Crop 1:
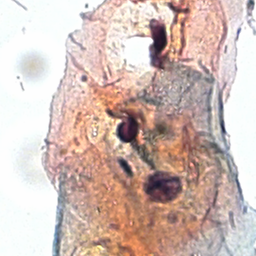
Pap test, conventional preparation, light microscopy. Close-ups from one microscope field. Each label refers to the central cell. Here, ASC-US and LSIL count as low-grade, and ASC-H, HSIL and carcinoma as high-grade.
Read as NILM.
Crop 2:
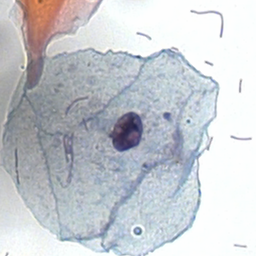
Read as NILM.